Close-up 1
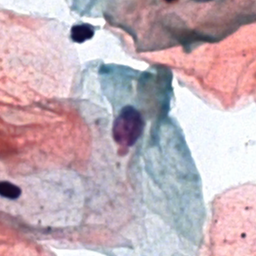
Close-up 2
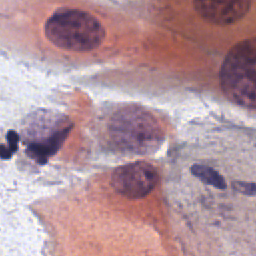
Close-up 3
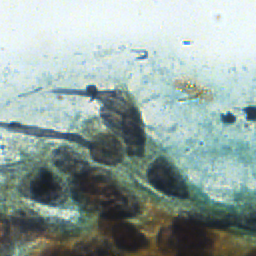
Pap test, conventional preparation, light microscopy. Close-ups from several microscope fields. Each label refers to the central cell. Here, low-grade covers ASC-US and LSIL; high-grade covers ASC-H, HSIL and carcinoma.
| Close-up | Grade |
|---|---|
| 1 | negative (NILM) |
| 2 | low-grade range, ASC-US to LSIL |
| 3 | high-grade range, ASC-H to squamous cell carcinoma |